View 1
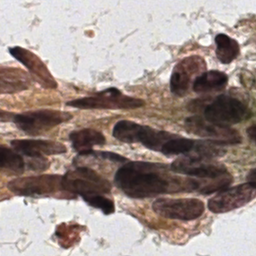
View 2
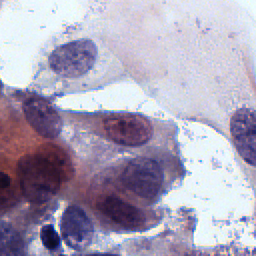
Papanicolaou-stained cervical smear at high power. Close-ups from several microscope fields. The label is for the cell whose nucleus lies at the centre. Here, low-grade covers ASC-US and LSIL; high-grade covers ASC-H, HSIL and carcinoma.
View 1: high-grade
View 2: high-grade